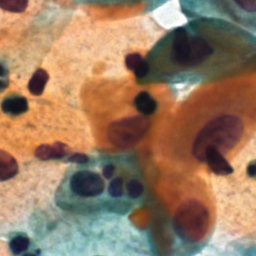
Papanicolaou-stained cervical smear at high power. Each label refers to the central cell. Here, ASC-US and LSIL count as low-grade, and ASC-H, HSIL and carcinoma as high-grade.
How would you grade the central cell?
Seen here: negative for intraepithelial lesion or malignancy (NILM).